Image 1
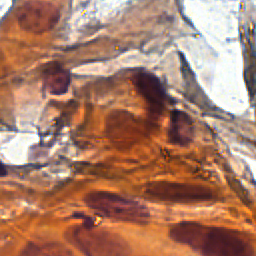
Pap test, conventional preparation, light microscopy.
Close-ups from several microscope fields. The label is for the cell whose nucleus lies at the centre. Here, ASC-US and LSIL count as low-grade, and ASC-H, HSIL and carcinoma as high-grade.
Grade: low-grade
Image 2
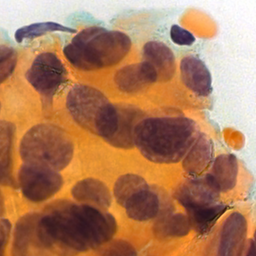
Grade: high-grade
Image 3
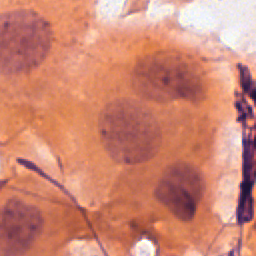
Grade: low-grade
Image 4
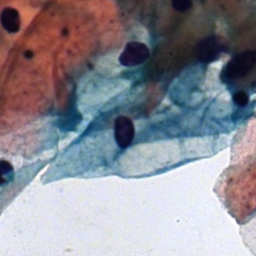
Grade: negative (NILM)